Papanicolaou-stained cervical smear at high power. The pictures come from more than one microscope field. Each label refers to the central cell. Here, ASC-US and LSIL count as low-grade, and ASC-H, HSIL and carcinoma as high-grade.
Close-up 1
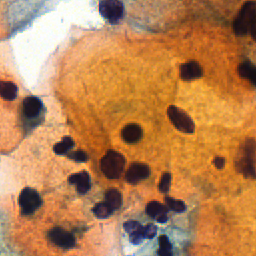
Seen here: negative (NILM).
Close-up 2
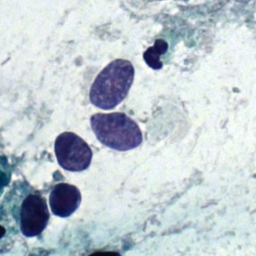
Interpretation: high-grade.
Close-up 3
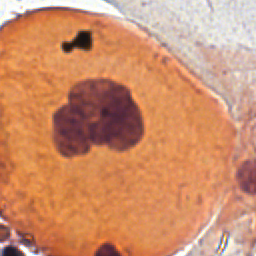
Atypical or low-grade squamous change (ASC-US or LSIL).
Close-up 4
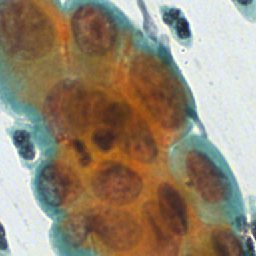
High-grade.
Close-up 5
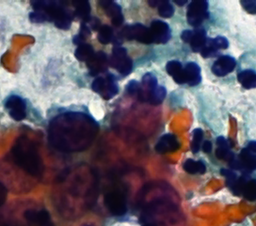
Read as high-grade.